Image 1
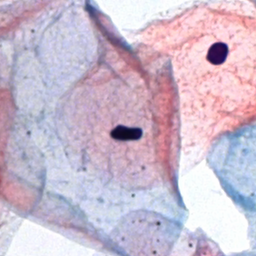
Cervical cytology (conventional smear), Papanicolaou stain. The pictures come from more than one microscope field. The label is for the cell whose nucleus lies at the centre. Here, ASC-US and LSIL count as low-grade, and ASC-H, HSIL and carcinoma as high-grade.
Read as negative (NILM).
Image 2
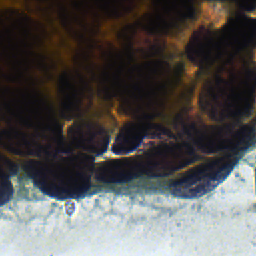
High-grade range, ASC-H to squamous cell carcinoma.
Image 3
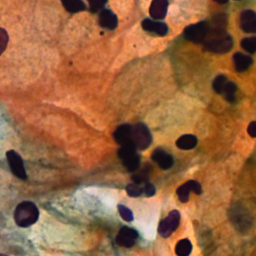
Seen here: negative (NILM).
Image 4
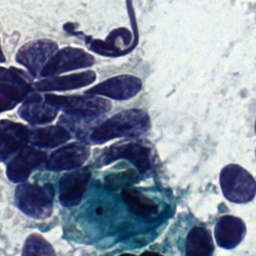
Classified as high-grade range, ASC-H to squamous cell carcinoma.